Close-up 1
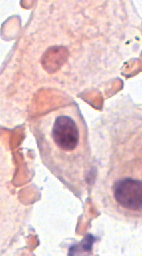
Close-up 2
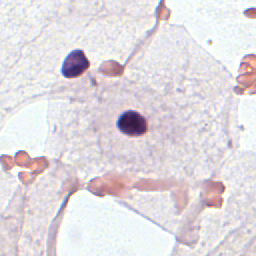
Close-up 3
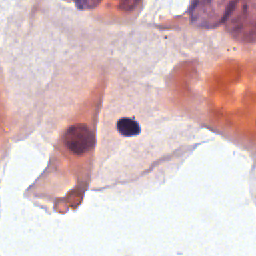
Pap test, conventional preparation, light microscopy.
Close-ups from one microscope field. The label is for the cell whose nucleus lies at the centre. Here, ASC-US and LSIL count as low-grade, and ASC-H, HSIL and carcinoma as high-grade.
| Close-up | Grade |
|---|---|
| 1 | negative (NILM) |
| 2 | negative (NILM) |
| 3 | negative (NILM) |